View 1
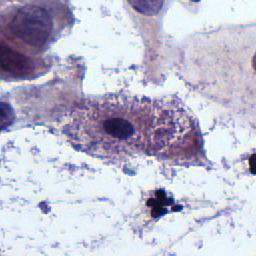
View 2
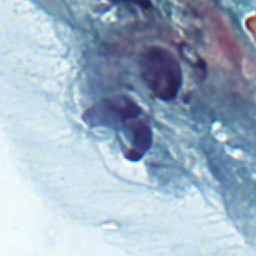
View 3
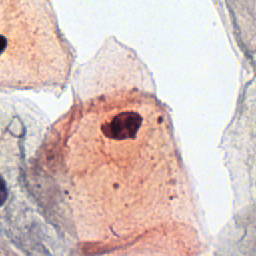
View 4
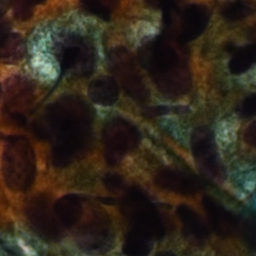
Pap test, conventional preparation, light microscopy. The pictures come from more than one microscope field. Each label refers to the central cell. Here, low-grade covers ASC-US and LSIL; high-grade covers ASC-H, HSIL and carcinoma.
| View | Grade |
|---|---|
| 1 | NILM |
| 2 | low-grade |
| 3 | NILM |
| 4 | high-grade (ASC-H or worse) |